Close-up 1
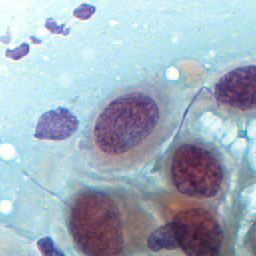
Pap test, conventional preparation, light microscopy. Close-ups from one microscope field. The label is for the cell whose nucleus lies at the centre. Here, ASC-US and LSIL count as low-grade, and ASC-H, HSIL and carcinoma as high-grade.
Grade: high-grade squamous abnormality (ASC-H, HSIL or carcinoma)
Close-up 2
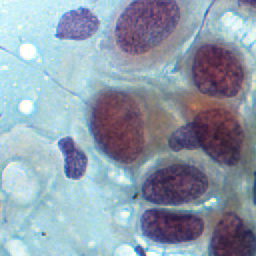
Grade: high-grade squamous abnormality (ASC-H, HSIL or carcinoma)
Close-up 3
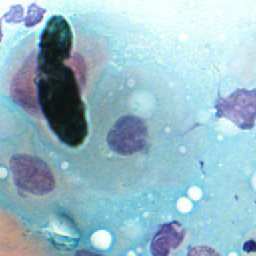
Grade: negative for intraepithelial lesion or malignancy (NILM)
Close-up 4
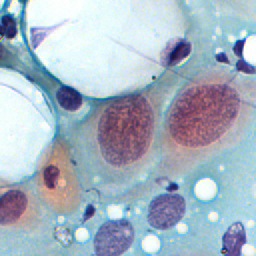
Grade: high-grade squamous abnormality (ASC-H, HSIL or carcinoma)
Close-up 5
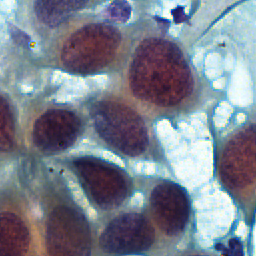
Grade: high-grade squamous abnormality (ASC-H, HSIL or carcinoma)
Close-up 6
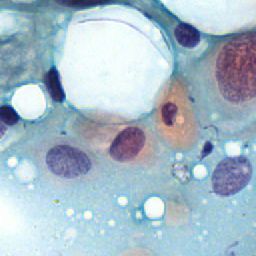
Grade: negative for intraepithelial lesion or malignancy (NILM)